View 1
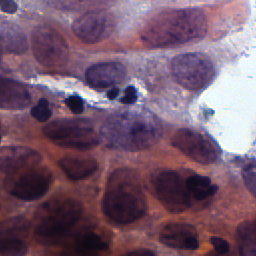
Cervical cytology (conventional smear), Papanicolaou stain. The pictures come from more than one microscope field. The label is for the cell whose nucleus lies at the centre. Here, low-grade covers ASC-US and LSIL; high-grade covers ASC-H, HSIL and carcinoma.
High-grade range, ASC-H to squamous cell carcinoma.
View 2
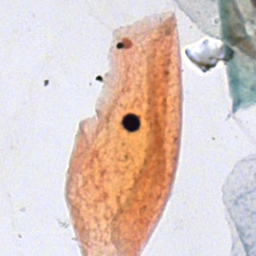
Interpretation: negative for intraepithelial lesion or malignancy (NILM).